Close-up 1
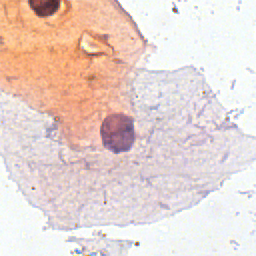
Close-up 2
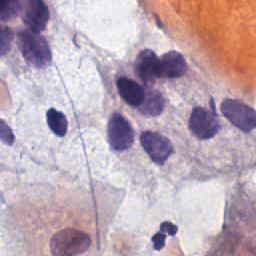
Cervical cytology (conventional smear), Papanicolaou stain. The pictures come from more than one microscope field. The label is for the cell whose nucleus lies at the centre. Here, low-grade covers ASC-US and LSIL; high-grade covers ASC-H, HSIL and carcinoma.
Close-up 1: NILM
Close-up 2: NILM